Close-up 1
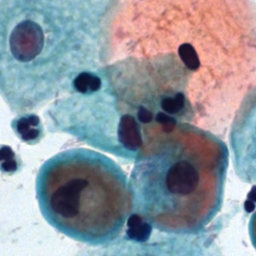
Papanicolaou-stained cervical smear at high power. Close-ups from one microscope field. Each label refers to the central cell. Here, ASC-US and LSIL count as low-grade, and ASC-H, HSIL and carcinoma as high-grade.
{"grade": "NILM"}
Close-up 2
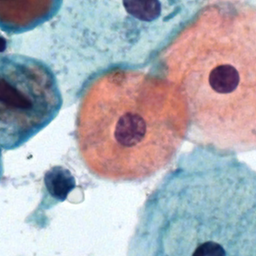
{"grade": "NILM"}
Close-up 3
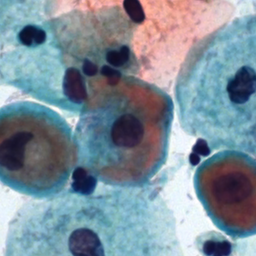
{"grade": "NILM"}
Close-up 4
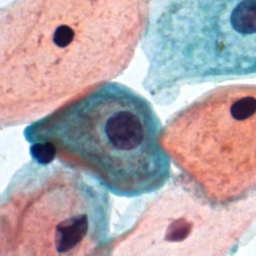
{"grade": "NILM"}
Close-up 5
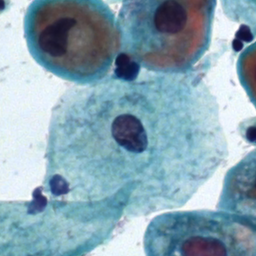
{"grade": "NILM"}
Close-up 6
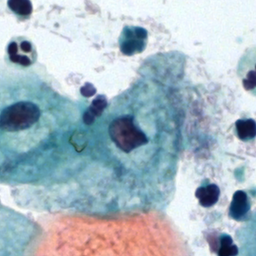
{"grade": "NILM"}
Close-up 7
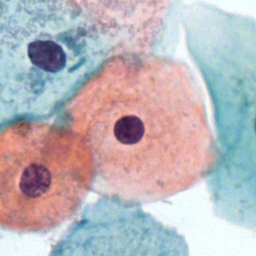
{"grade": "NILM"}
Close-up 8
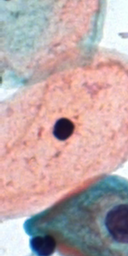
{"grade": "NILM"}